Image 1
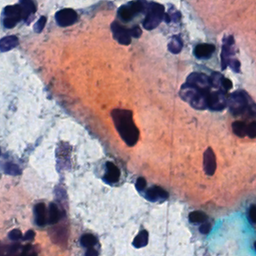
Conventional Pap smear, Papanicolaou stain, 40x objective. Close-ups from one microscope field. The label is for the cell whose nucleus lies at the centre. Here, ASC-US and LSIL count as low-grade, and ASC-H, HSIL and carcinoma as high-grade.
Classified as negative for intraepithelial lesion or malignancy (NILM).
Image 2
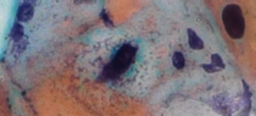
Negative for intraepithelial lesion or malignancy (NILM).
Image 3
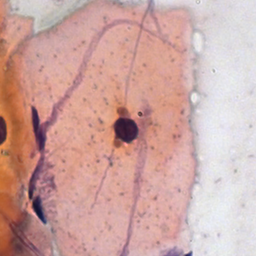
Seen here: negative for intraepithelial lesion or malignancy (NILM).
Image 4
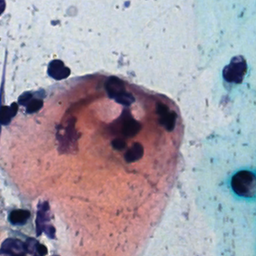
Negative for intraepithelial lesion or malignancy (NILM).
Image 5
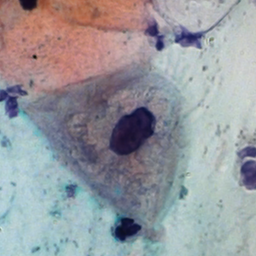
Classified as low-grade.
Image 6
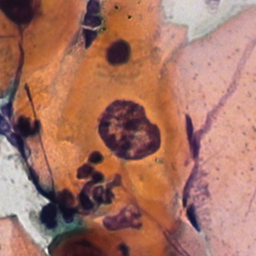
Seen here: low-grade.